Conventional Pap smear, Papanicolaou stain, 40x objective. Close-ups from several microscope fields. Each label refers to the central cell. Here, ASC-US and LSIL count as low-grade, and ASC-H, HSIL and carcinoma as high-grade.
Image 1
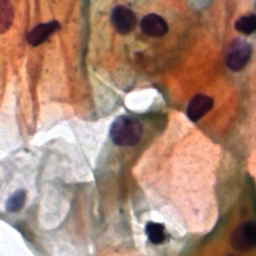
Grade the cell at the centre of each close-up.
Seen here: NILM.
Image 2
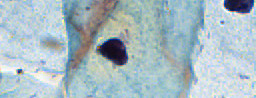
Seen here: NILM.
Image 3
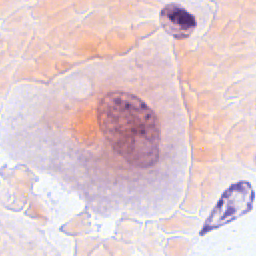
Read as low-grade (ASC-US or LSIL).
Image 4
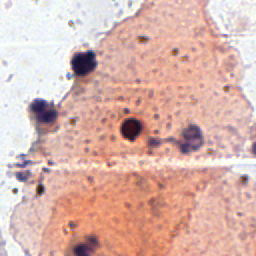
Read as NILM.
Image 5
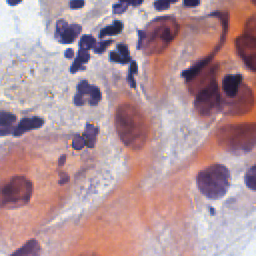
Read as NILM.